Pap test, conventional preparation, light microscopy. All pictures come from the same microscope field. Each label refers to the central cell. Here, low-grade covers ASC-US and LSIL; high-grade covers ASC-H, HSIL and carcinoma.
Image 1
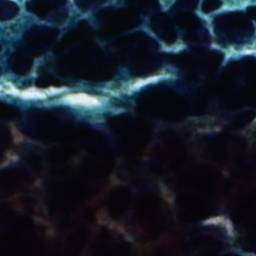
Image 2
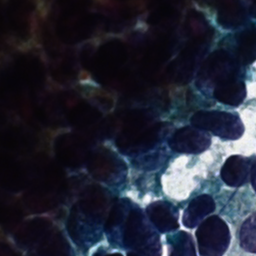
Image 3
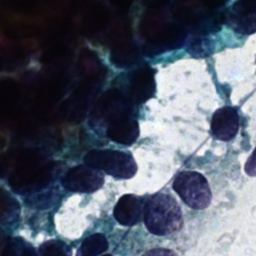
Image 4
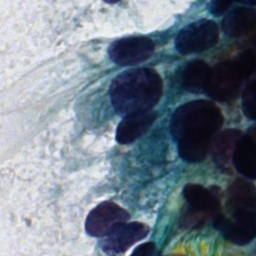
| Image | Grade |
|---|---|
| 1 | high-grade (ASC-H or worse) |
| 2 | high-grade (ASC-H or worse) |
| 3 | high-grade (ASC-H or worse) |
| 4 | high-grade (ASC-H or worse) |